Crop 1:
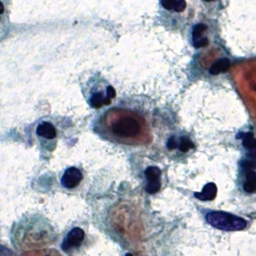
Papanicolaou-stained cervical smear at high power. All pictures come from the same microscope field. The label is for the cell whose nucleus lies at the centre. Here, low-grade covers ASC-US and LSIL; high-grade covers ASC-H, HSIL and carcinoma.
High-grade squamous abnormality (ASC-H, HSIL or carcinoma).
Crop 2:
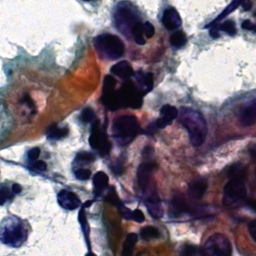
High-grade squamous abnormality (ASC-H, HSIL or carcinoma).